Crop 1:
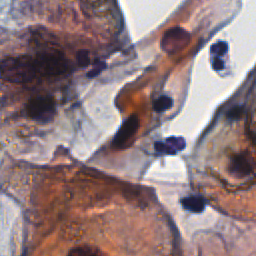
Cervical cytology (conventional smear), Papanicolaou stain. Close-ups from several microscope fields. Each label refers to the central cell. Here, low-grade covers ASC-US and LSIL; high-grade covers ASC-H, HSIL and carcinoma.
Grade: NILM
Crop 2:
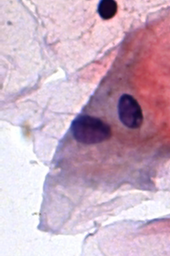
Grade: NILM
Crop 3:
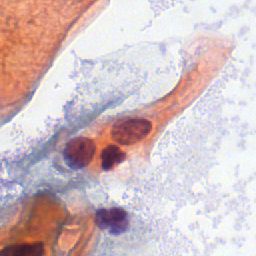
Grade: NILM
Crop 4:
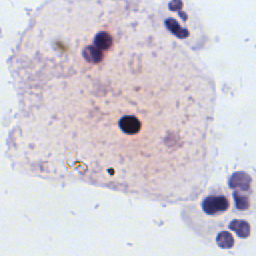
Grade: NILM
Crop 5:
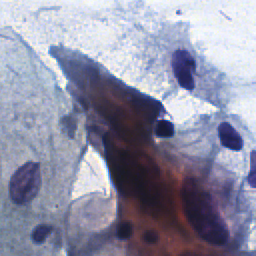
Grade: atypical or low-grade squamous change (ASC-US or LSIL)